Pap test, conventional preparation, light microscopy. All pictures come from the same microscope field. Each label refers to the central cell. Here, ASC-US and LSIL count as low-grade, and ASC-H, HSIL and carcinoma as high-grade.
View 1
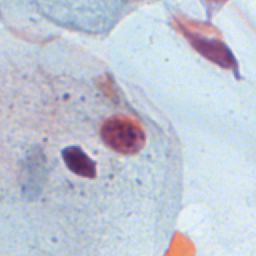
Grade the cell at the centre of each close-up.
Negative for intraepithelial lesion or malignancy (NILM).
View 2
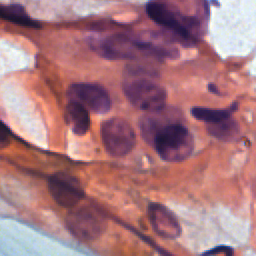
Seen here: negative for intraepithelial lesion or malignancy (NILM).
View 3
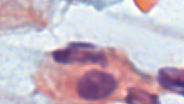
Seen here: negative for intraepithelial lesion or malignancy (NILM).
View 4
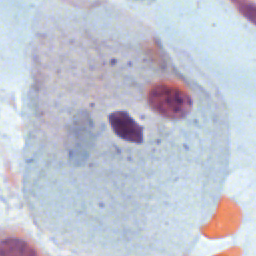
Read as negative for intraepithelial lesion or malignancy (NILM).
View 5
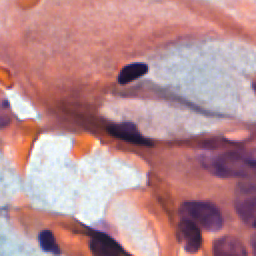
Seen here: negative for intraepithelial lesion or malignancy (NILM).
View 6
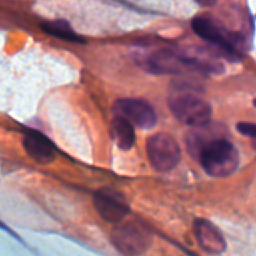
Seen here: negative for intraepithelial lesion or malignancy (NILM).